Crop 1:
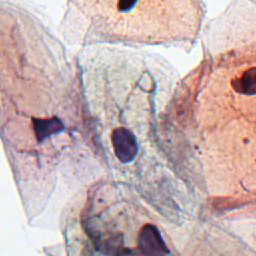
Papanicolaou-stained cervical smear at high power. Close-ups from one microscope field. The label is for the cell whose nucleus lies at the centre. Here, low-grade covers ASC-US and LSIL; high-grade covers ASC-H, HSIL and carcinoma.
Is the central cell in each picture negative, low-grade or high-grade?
Read as NILM.
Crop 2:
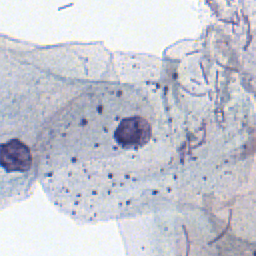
Interpretation: NILM.
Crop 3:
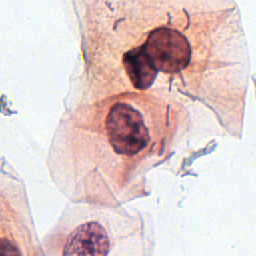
Read as low-grade range, ASC-US to LSIL.